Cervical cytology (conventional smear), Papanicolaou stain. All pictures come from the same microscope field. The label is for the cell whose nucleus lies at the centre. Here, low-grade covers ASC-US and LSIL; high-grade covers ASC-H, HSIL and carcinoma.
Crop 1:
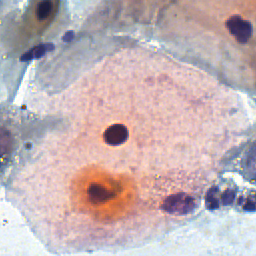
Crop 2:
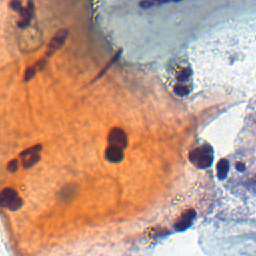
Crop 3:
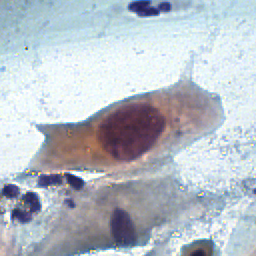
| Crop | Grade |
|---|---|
| 1 | NILM |
| 2 | NILM |
| 3 | low-grade |